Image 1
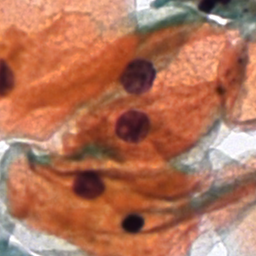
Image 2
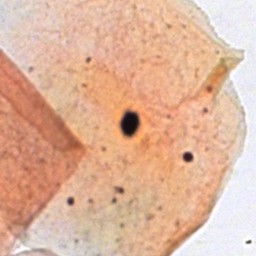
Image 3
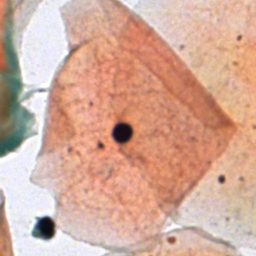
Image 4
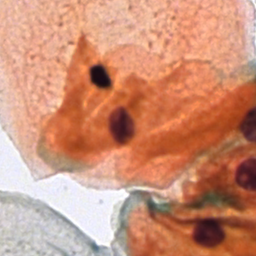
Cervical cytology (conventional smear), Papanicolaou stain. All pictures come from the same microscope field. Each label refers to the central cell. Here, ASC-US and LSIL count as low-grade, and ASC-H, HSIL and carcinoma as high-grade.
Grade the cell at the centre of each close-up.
Image 1: negative for intraepithelial lesion or malignancy (NILM)
Image 2: negative for intraepithelial lesion or malignancy (NILM)
Image 3: negative for intraepithelial lesion or malignancy (NILM)
Image 4: negative for intraepithelial lesion or malignancy (NILM)